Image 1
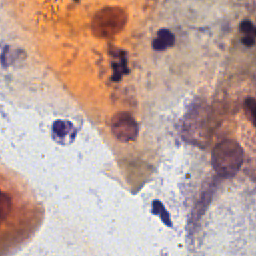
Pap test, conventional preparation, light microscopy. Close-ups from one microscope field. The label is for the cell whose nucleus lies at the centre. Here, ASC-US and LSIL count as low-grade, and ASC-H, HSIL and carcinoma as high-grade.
{"grade": "NILM"}
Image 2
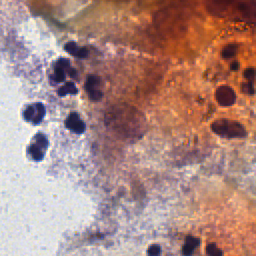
{"grade": "NILM"}
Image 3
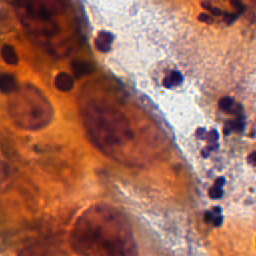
{"grade": "low-grade"}
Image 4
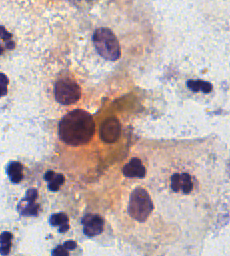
{"grade": "NILM"}
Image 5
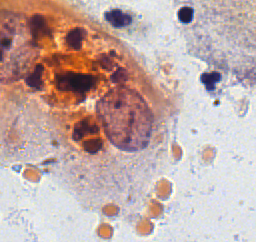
{"grade": "low-grade"}
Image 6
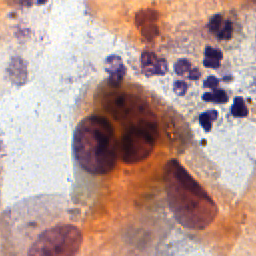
{"grade": "low-grade"}